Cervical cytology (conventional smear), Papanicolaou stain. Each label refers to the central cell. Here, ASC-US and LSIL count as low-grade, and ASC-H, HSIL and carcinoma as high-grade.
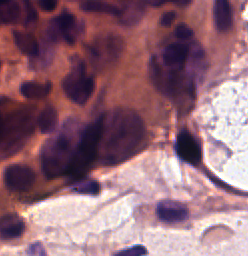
Interpretation: low-grade (ASC-US or LSIL).